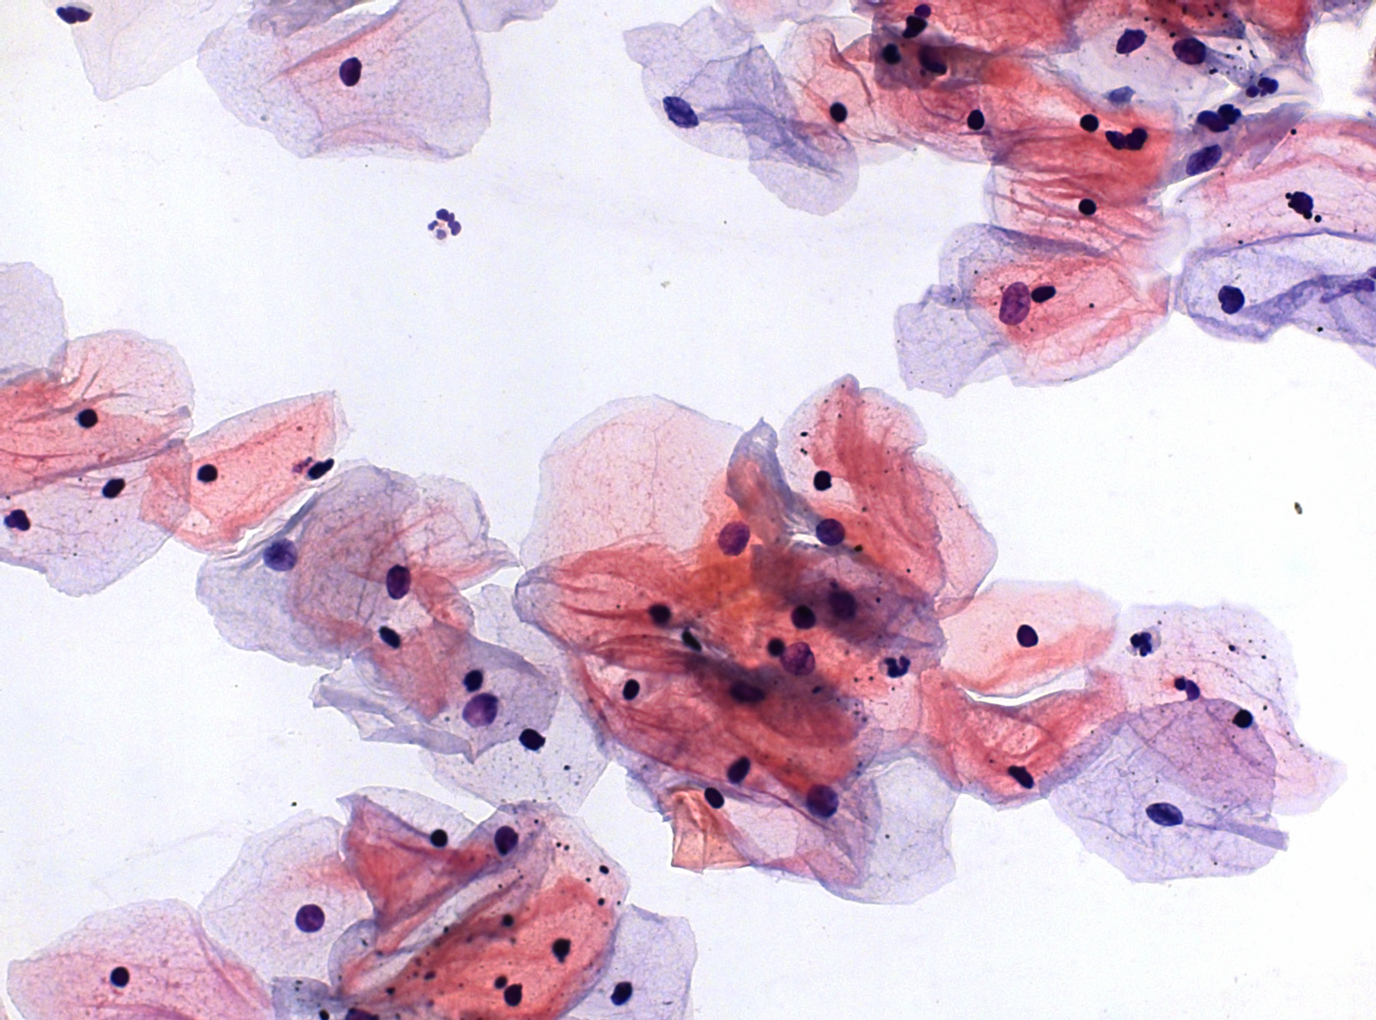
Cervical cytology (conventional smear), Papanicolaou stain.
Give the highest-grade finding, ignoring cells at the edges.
Negative for intraepithelial lesion or malignancy (NILM).
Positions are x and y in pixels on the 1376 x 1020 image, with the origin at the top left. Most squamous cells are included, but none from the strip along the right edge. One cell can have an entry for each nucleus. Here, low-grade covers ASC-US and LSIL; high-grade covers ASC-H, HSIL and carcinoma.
- x=924, y=9: NILM
- x=1130, y=38: NILM
- x=1193, y=48: NILM
- x=350, y=66: NILM
- x=838, y=109: NILM
- x=682, y=113: NILM
- x=977, y=118: NILM
- x=1090, y=120: NILM
- x=1204, y=158: NILM
- x=1091, y=204: NILM
- x=1044, y=292: NILM
- x=1233, y=298: NILM
- x=1018, y=304: NILM
- x=89, y=417: NILM
- x=209, y=469: NILM
- x=824, y=479: NILM
- x=115, y=488: NILM
- x=829, y=528: NILM
- x=734, y=536: NILM
- x=283, y=553: NILM
- x=402, y=581: NILM
- x=844, y=602: NILM
- x=662, y=609: NILM
- x=804, y=612: NILM
- x=1028, y=634: NILM
- x=389, y=635: NILM
- x=694, y=636: NILM
- x=776, y=646: NILM
- x=800, y=655: NILM
- x=477, y=677: NILM
- x=631, y=688: NILM
- x=746, y=690: NILM
- x=484, y=707: NILM
- x=1246, y=716: NILM
- x=535, y=735: NILM
- x=739, y=768: NILM
- x=1023, y=774: NILM
- x=716, y=795: NILM
- x=821, y=798: NILM
- x=1168, y=814: NILM
- x=441, y=838: NILM
- x=507, y=838: NILM
- x=313, y=916: NILM
- x=563, y=943: NILM
- x=121, y=975: NILM
- x=624, y=991: NILM
- x=514, y=993: NILM
- x=360, y=1019: NILM
Listed nuclei by grade: 48 NILM.